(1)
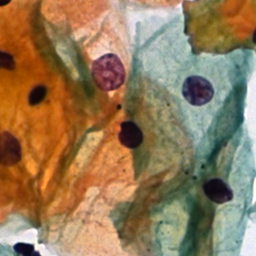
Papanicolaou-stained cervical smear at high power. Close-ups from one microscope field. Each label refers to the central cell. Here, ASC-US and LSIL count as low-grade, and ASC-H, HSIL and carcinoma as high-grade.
{"grade": "NILM"}
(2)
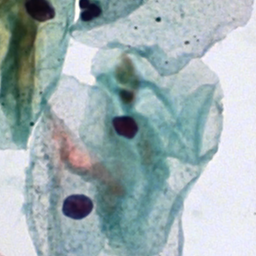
{"grade": "NILM"}
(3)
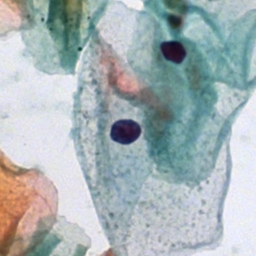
{"grade": "NILM"}
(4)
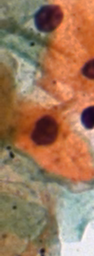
{"grade": "NILM"}
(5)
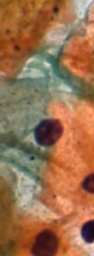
{"grade": "NILM"}
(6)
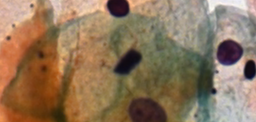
{"grade": "NILM"}